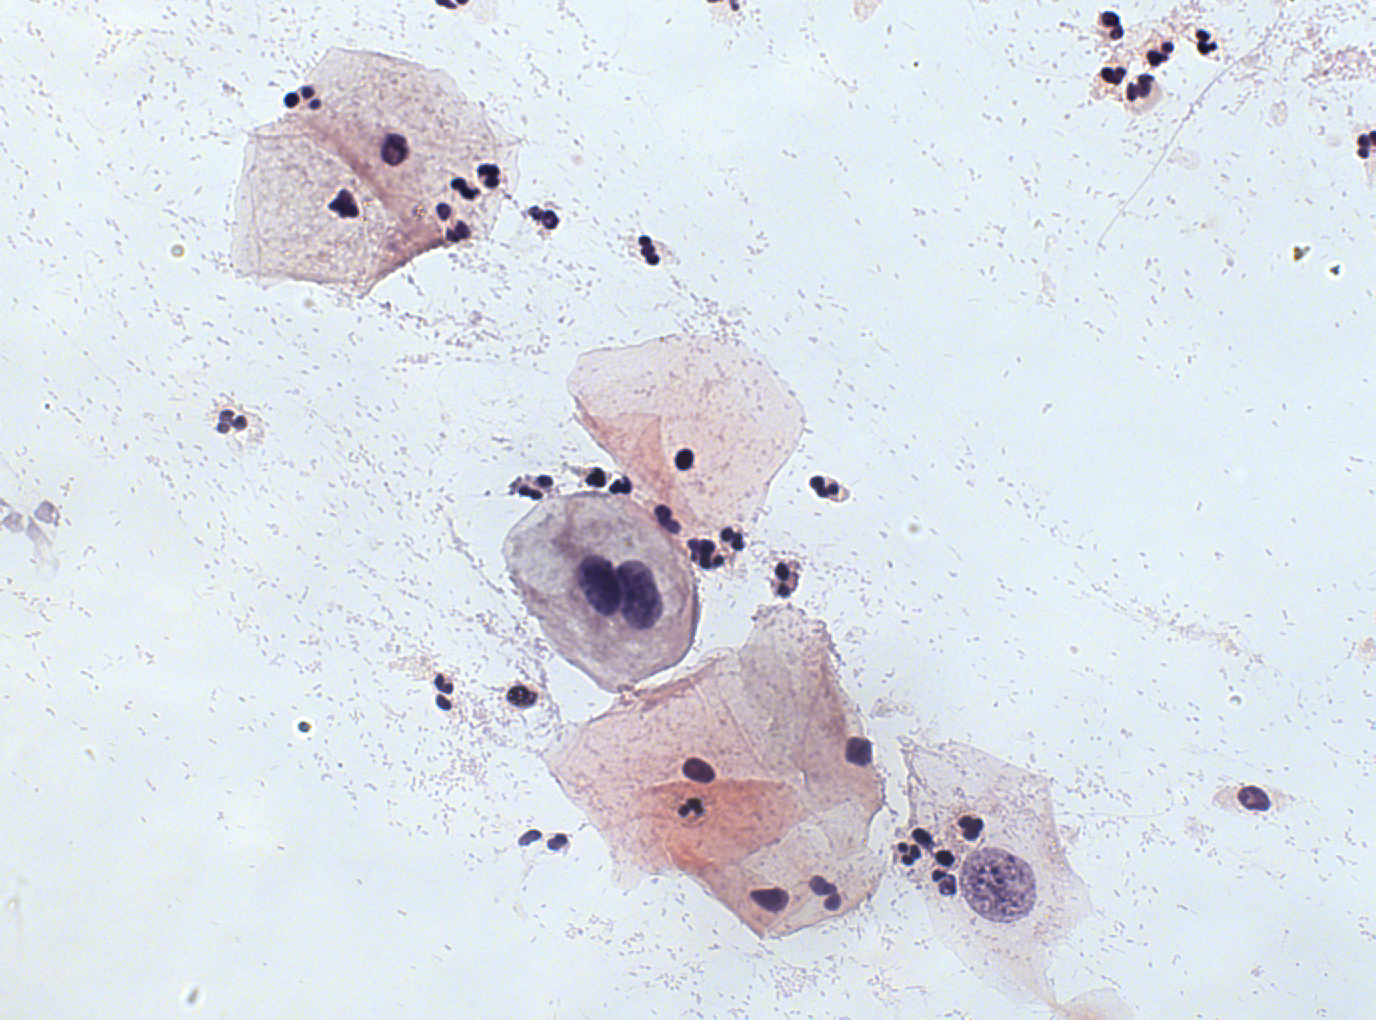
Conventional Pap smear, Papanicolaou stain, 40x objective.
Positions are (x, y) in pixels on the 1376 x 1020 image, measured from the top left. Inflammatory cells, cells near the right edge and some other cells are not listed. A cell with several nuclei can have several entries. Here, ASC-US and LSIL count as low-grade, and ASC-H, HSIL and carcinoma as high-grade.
Atypical or low-grade squamous change (ASC-US or LSIL): (609, 585); (645, 600); (998, 890)
Negative for intraepithelial lesion or malignancy (NILM): (393, 140); (348, 207); (679, 465); (854, 751); (703, 757); (770, 895)
Listed nuclei by grade: 6 NILM and 3 low-grade.
Most severe finding listed: low-grade (ASC-US or LSIL).